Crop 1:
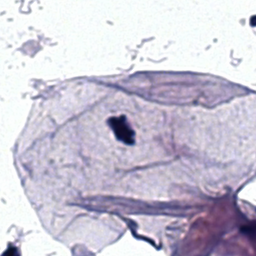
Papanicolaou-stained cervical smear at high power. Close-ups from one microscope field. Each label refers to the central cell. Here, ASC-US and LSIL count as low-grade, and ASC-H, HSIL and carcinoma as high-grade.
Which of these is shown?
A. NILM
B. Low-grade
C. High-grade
A. NILM
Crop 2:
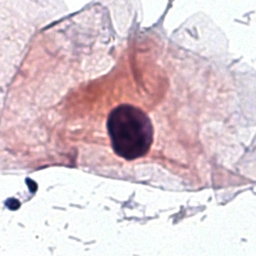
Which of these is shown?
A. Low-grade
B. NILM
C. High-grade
A. Low-grade